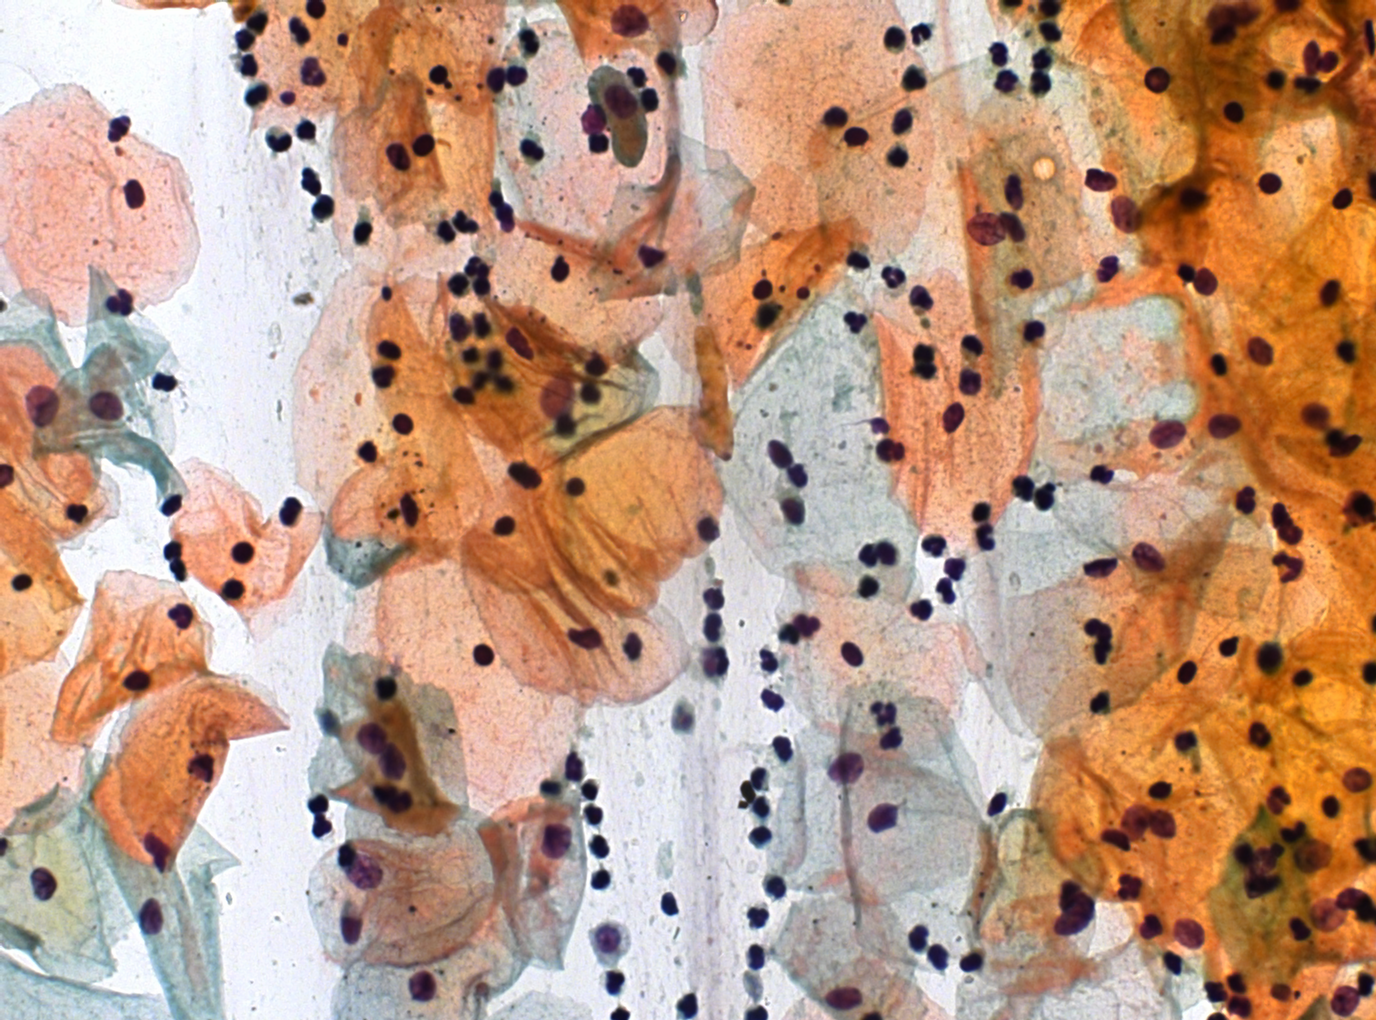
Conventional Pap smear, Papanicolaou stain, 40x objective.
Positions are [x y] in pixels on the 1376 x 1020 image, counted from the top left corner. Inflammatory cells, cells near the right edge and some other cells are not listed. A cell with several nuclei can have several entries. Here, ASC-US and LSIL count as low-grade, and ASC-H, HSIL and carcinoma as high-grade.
NILM: [318 6]; [631 20]; [440 76]; [1154 80]; [624 101]; [1235 115]; [595 123]; [859 136]; [425 145]; [398 155]; [1270 180]; [1100 181]; [135 194]; [1130 213]; [981 225]; [645 253]; [561 270]; [1206 275]; [761 283]; [1221 367]; [553 398]; [40 400]; [112 403]; [956 411]; [409 417]; [1222 424]; [1166 431]; [507 518]; [1152 554]; [245 555]; [1101 566]; [19 581]; [585 634]; [1234 645]; [483 650]; [853 653]; [1192 668]; [137 679]; [371 734]; [394 756]; [846 763]; [198 777]; [1165 788]; [888 807]; [1171 821]; [1135 822]; [557 838]; [365 873]; [44 882]; [153 914]; [1078 914]; [1195 933]; [610 936]; [428 985]; [841 995]
Most severe finding listed: negative for intraepithelial lesion or malignancy (NILM).